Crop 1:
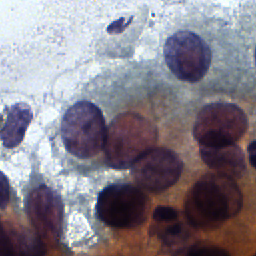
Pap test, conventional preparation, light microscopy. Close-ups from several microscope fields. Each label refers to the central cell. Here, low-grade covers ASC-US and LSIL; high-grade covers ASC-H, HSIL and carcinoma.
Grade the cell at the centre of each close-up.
Classified as high-grade (ASC-H or worse).
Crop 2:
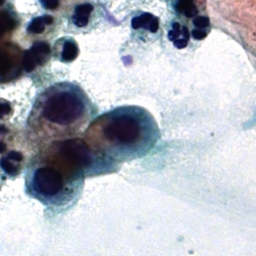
Read as high-grade (ASC-H or worse).
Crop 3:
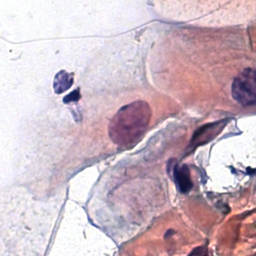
Read as negative for intraepithelial lesion or malignancy (NILM).
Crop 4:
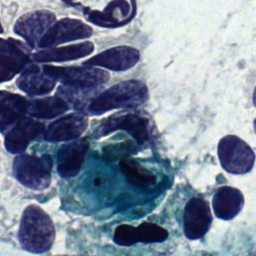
Read as high-grade (ASC-H or worse).
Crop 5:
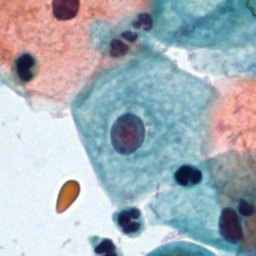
Classified as negative for intraepithelial lesion or malignancy (NILM).
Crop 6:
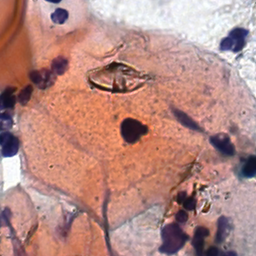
Classified as negative for intraepithelial lesion or malignancy (NILM).